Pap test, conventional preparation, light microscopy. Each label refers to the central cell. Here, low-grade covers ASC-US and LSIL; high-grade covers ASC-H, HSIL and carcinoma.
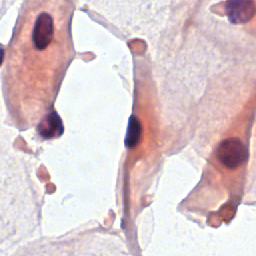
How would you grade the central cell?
Negative for intraepithelial lesion or malignancy (NILM).